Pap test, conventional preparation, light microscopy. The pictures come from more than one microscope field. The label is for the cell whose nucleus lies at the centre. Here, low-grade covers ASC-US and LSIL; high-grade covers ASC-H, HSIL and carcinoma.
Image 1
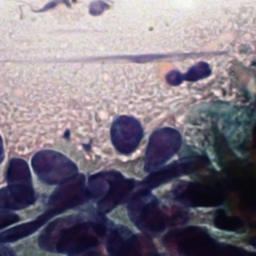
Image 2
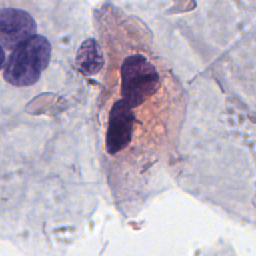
Image 1: high-grade range, ASC-H to squamous cell carcinoma
Image 2: atypical or low-grade squamous change (ASC-US or LSIL)